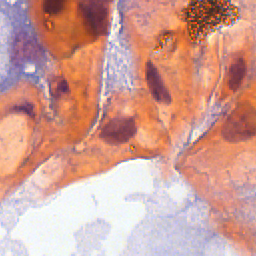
Papanicolaou-stained cervical smear at high power.
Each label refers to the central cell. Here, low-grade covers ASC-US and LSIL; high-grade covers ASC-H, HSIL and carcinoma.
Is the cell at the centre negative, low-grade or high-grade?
Classified as NILM.